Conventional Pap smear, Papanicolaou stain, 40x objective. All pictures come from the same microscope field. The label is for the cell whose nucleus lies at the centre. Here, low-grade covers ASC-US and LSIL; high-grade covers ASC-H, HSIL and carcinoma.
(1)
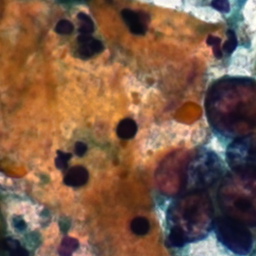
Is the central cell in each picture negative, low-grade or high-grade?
Interpretation: negative for intraepithelial lesion or malignancy (NILM).
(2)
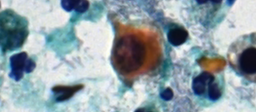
High-grade squamous abnormality (ASC-H, HSIL or carcinoma).
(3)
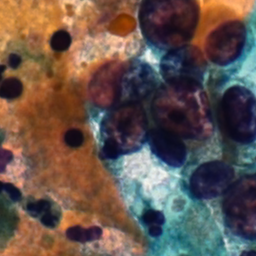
Interpretation: high-grade squamous abnormality (ASC-H, HSIL or carcinoma).
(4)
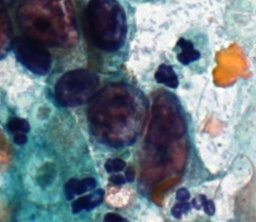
Seen here: high-grade squamous abnormality (ASC-H, HSIL or carcinoma).
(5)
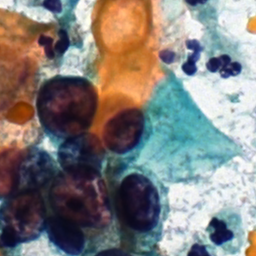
Read as high-grade squamous abnormality (ASC-H, HSIL or carcinoma).